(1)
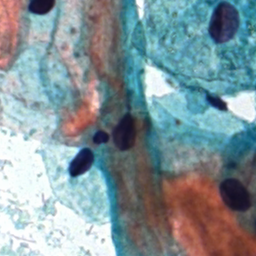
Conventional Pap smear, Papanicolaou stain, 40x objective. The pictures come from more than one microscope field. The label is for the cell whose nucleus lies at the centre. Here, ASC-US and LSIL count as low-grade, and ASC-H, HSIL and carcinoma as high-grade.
Interpretation: negative (NILM).
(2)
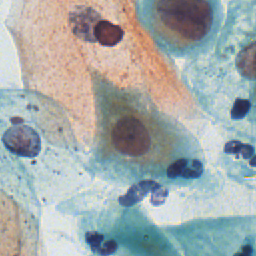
Read as negative (NILM).
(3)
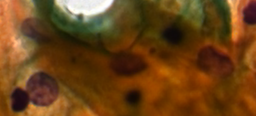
Seen here: negative (NILM).
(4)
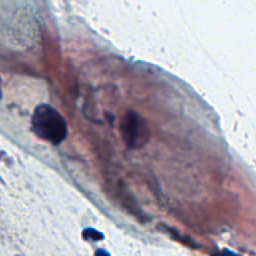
Read as negative (NILM).